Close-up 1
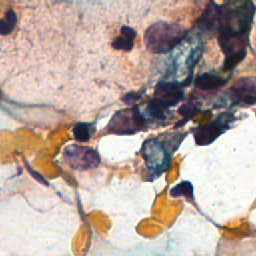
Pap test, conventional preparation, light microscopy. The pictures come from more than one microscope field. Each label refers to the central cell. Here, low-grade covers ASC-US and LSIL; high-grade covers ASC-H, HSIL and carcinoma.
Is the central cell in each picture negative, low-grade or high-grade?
Seen here: negative (NILM).
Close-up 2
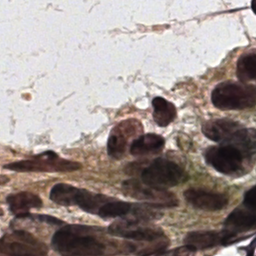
Seen here: high-grade squamous abnormality (ASC-H, HSIL or carcinoma).
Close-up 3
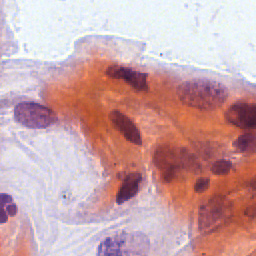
Classified as low-grade.
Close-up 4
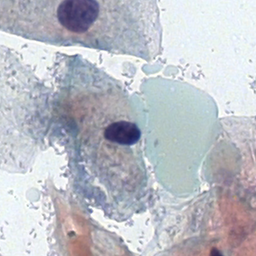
Read as negative (NILM).